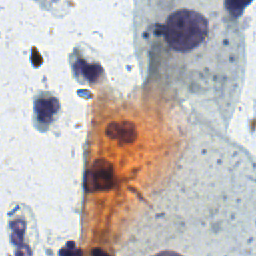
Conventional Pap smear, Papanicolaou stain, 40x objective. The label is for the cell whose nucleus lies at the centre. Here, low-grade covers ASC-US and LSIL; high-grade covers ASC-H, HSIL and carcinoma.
Negative (NILM).